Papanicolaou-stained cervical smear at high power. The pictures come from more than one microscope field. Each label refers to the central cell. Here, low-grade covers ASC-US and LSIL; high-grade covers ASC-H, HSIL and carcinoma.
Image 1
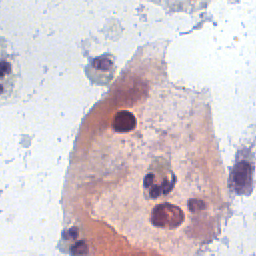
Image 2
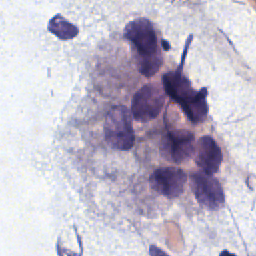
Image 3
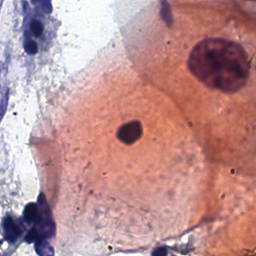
Image 1: negative for intraepithelial lesion or malignancy (NILM)
Image 2: negative for intraepithelial lesion or malignancy (NILM)
Image 3: negative for intraepithelial lesion or malignancy (NILM)